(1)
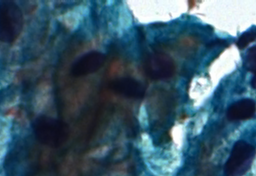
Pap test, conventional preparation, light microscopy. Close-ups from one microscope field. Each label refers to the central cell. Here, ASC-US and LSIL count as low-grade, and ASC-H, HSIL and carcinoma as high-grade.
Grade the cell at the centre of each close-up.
Read as NILM.
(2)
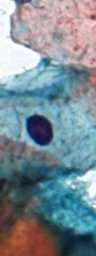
Read as NILM.
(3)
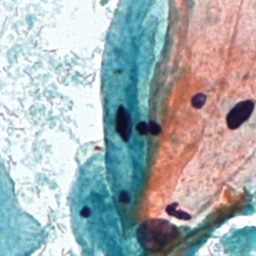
Classified as NILM.
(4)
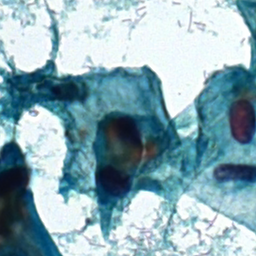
NILM.
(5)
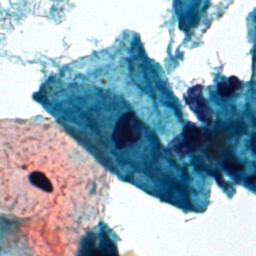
Read as NILM.